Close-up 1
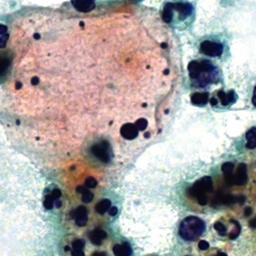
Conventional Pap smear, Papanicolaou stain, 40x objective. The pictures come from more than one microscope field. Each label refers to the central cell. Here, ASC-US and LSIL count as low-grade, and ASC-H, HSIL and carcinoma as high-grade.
Seen here: negative for intraepithelial lesion or malignancy (NILM).
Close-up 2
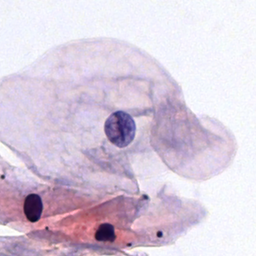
Read as negative for intraepithelial lesion or malignancy (NILM).